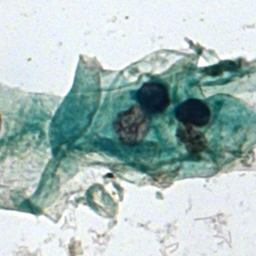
Papanicolaou-stained cervical smear at high power.
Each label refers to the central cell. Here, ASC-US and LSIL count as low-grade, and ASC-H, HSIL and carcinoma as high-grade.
Negative (NILM).